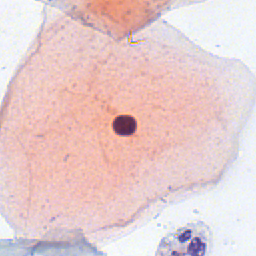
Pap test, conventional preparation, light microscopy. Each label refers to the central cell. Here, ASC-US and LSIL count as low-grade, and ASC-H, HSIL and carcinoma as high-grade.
Classified as NILM.